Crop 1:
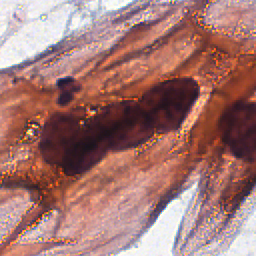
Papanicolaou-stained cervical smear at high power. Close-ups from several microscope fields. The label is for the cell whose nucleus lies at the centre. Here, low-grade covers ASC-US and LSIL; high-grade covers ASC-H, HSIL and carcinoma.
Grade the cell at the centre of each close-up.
Read as low-grade (ASC-US or LSIL).
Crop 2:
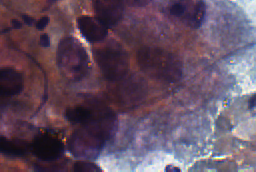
Negative for intraepithelial lesion or malignancy (NILM).
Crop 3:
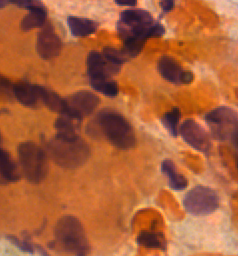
Negative for intraepithelial lesion or malignancy (NILM).
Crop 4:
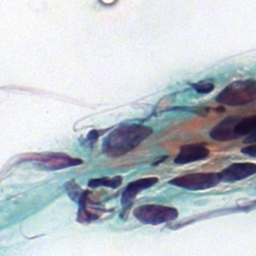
Seen here: high-grade squamous abnormality (ASC-H, HSIL or carcinoma).